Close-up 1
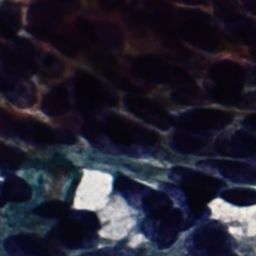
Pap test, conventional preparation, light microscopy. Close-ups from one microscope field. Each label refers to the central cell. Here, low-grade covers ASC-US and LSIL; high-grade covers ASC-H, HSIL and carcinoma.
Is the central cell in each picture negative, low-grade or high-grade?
Read as high-grade (ASC-H or worse).
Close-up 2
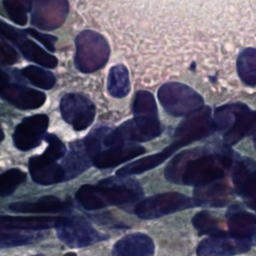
Read as high-grade (ASC-H or worse).
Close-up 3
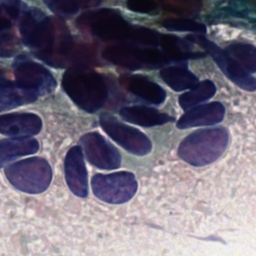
Read as high-grade (ASC-H or worse).
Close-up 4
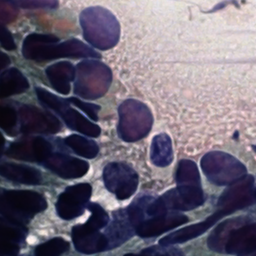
Classified as high-grade (ASC-H or worse).
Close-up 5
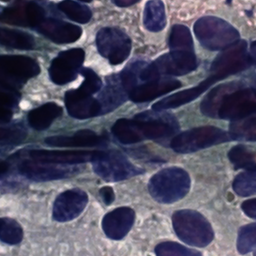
Interpretation: high-grade (ASC-H or worse).
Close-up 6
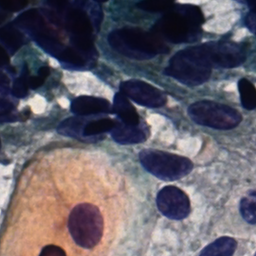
Read as high-grade (ASC-H or worse).